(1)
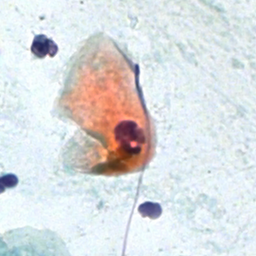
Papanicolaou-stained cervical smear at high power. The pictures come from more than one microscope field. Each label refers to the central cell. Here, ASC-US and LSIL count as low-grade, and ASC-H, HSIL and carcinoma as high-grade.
Read as negative (NILM).
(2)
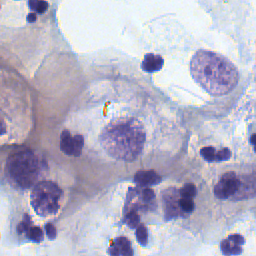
Interpretation: low-grade.
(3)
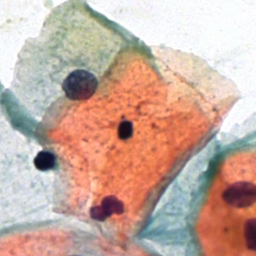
Seen here: negative (NILM).
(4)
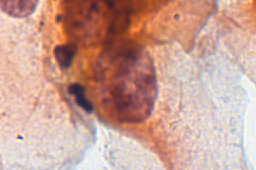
Classified as low-grade.
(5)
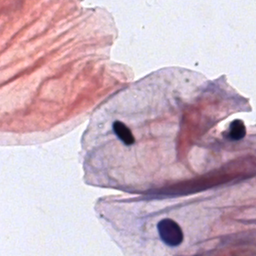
Negative (NILM).
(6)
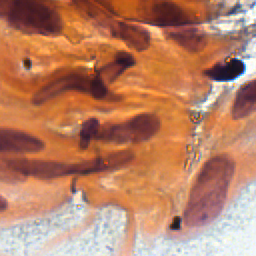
Classified as low-grade.